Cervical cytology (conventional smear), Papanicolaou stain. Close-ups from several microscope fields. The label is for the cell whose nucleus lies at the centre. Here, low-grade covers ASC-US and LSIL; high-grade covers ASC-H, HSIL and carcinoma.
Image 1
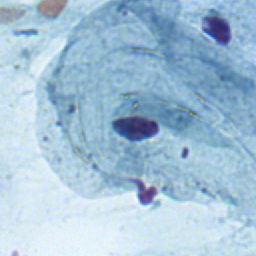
{"grade": "NILM"}
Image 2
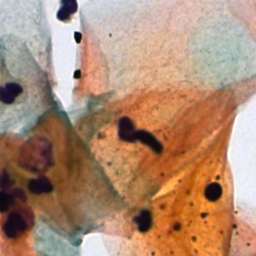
{"grade": "NILM"}
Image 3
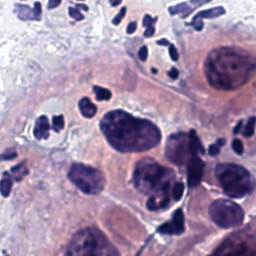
{"grade": "low-grade"}
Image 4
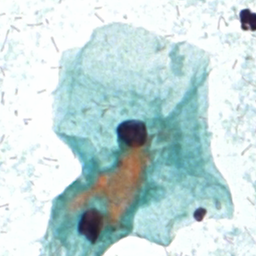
{"grade": "NILM"}